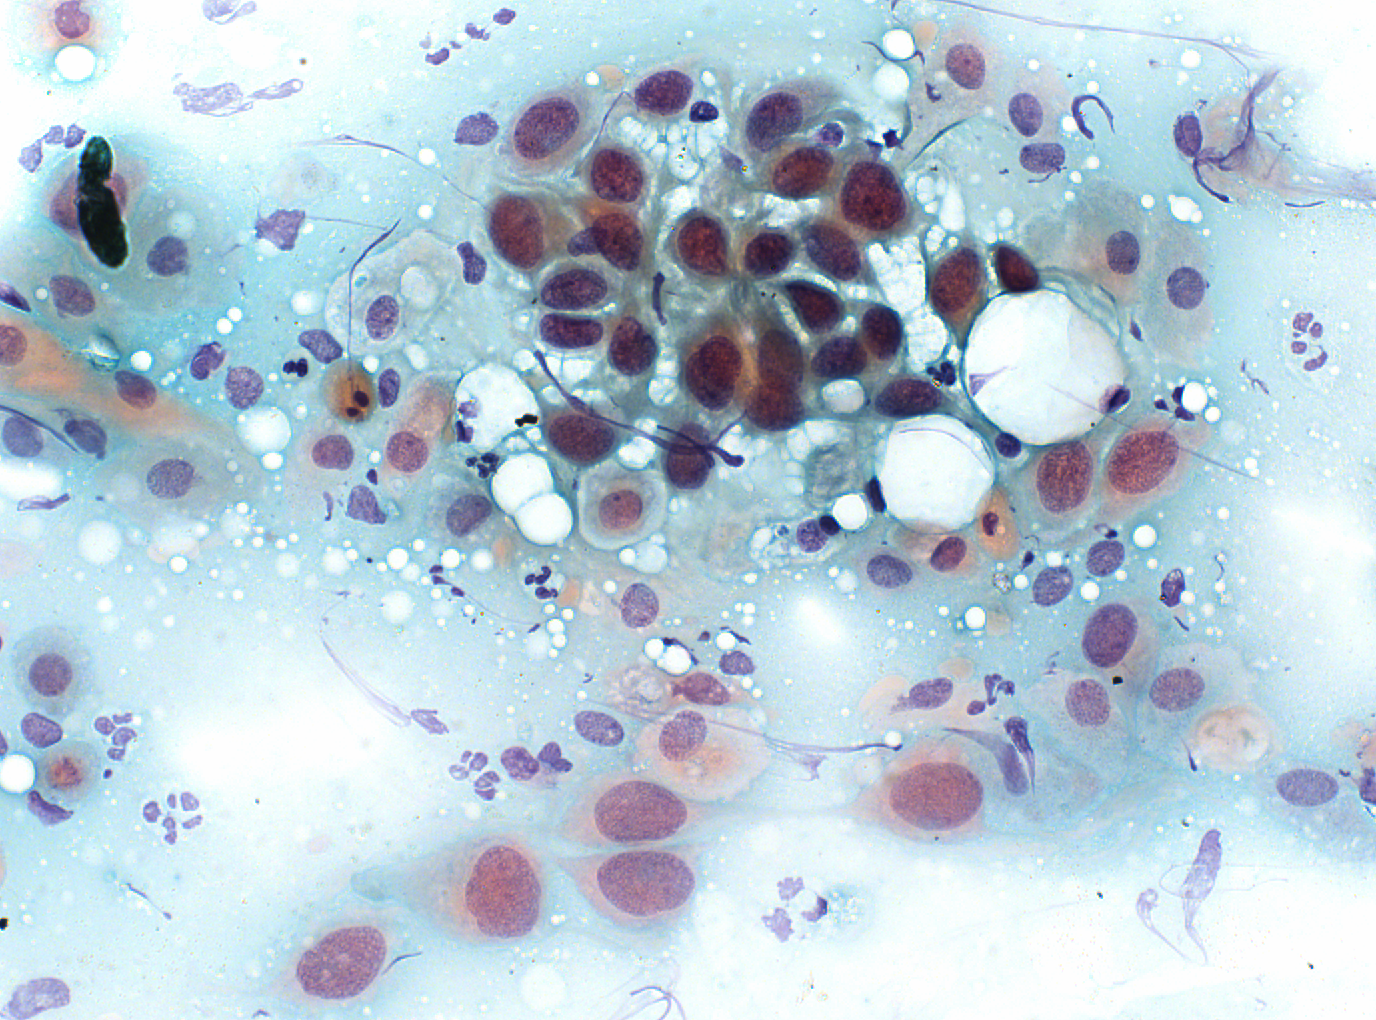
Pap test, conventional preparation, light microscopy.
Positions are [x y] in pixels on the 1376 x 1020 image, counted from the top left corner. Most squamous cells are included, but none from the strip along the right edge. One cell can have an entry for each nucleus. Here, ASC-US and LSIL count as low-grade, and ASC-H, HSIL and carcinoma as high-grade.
NILM at [963 65]
High-grade at [667 90]
High-grade at [777 119]
NILM at [1018 123]
NILM at [474 130]
High-grade at [548 133]
NILM at [1188 139]
NILM at [1040 150]
High-grade at [809 173]
High-grade at [612 175]
High-grade at [879 199]
High-grade at [527 233]
High-grade at [615 240]
High-grade at [707 243]
NILM at [1115 248]
NILM at [168 249]
High-grade at [762 252]
High-grade at [840 252]
High-grade at [1024 270]
High-grade at [579 282]
High-grade at [958 285]
NILM at [1179 290]
NILM at [69 297]
High-grade at [823 308]
NILM at [377 313]
High-grade at [884 330]
High-grade at [570 332]
High-grade at [638 347]
NILM at [329 350]
High-grade at [780 359]
High-grade at [725 360]
High-grade at [842 360]
High-grade at [712 382]
NILM at [380 384]
NILM at [145 394]
NILM at [254 397]
High-grade at [912 397]
High-grade at [775 398]
NILM at [103 432]
NILM at [45 437]
High-grade at [577 440]
NILM at [340 447]
NILM at [413 462]
High-grade at [1148 462]
High-grade at [688 465]
NILM at [172 475]
High-grade at [1067 475]
NILM at [467 513]
NILM at [628 515]
NILM at [949 538]
NILM at [814 542]
NILM at [1102 560]
NILM at [892 573]
NILM at [1039 593]
NILM at [645 609]
High-grade at [1103 635]
NILM at [700 678]
NILM at [50 682]
NILM at [1163 687]
NILM at [1103 695]
NILM at [934 697]
NILM at [58 717]
NILM at [605 719]
NILM at [694 722]
High-grade at [935 798]
High-grade at [635 822]
High-grade at [653 894]
High-grade at [499 897]
High-grade at [345 961]
Listed nuclei by grade: 35 NILM and 34 high-grade.
Most severe finding listed: high-grade squamous abnormality (ASC-H, HSIL or carcinoma).